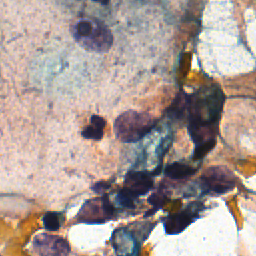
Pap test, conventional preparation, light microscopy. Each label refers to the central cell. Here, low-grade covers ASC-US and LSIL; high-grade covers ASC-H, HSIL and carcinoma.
{"grade": "NILM"}